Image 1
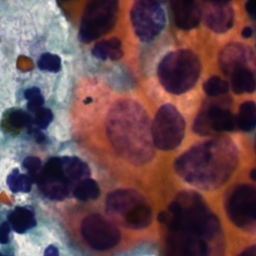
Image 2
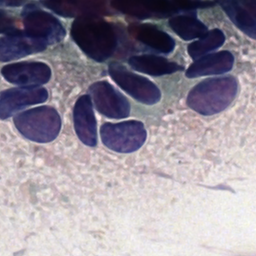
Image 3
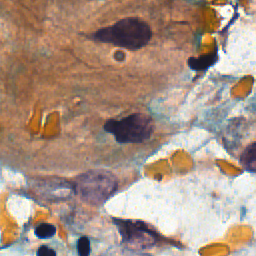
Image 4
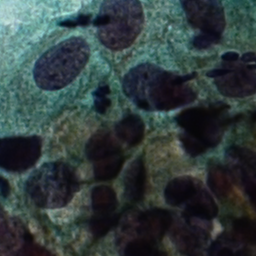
Conventional Pap smear, Papanicolaou stain, 40x objective.
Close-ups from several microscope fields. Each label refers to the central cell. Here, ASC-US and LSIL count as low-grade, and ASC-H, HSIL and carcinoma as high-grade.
Image 1: high-grade (ASC-H or worse)
Image 2: high-grade (ASC-H or worse)
Image 3: low-grade (ASC-US or LSIL)
Image 4: high-grade (ASC-H or worse)